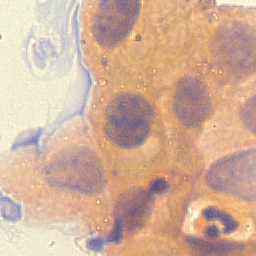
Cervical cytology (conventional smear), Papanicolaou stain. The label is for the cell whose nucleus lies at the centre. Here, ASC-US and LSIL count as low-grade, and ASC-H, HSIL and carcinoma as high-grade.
Grade: low-grade